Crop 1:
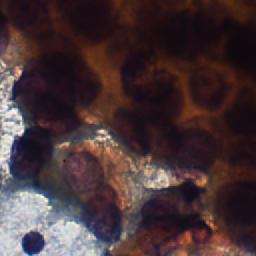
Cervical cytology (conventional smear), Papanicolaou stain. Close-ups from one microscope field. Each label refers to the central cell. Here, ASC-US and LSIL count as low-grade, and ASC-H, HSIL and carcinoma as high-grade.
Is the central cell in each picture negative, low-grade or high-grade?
Read as high-grade range, ASC-H to squamous cell carcinoma.
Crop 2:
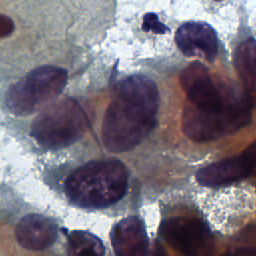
High-grade range, ASC-H to squamous cell carcinoma.
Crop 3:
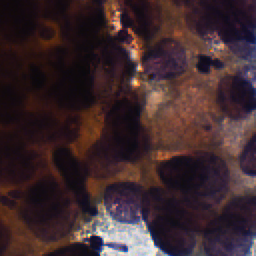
Read as high-grade range, ASC-H to squamous cell carcinoma.
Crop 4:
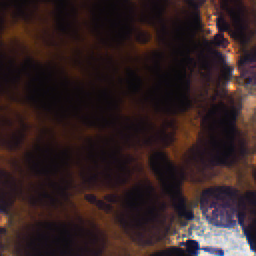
Interpretation: high-grade range, ASC-H to squamous cell carcinoma.